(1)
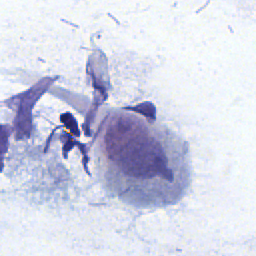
Cervical cytology (conventional smear), Papanicolaou stain.
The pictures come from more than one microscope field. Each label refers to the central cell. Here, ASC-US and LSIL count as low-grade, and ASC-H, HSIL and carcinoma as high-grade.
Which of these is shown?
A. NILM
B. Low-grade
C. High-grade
B. Low-grade
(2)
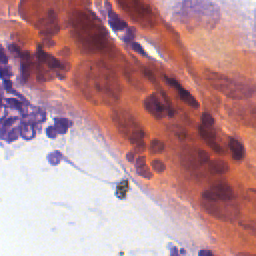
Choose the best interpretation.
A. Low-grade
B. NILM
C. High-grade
A. Low-grade
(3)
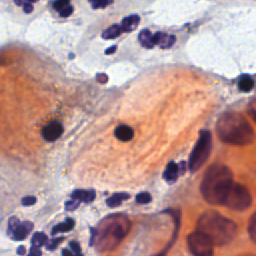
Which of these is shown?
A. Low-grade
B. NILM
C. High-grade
B. NILM